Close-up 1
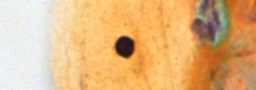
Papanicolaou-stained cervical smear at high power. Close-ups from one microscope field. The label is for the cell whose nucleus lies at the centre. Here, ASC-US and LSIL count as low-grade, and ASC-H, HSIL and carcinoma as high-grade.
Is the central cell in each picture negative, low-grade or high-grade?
Negative (NILM).
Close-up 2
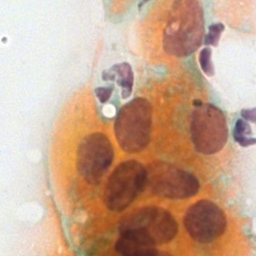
Read as high-grade range, ASC-H to squamous cell carcinoma.